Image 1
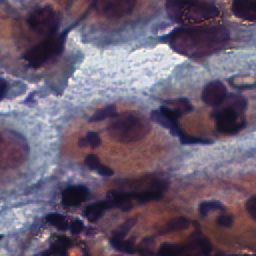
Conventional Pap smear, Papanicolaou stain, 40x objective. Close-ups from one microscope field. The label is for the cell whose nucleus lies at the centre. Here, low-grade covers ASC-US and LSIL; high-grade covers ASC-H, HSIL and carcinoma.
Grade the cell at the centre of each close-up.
Read as negative for intraepithelial lesion or malignancy (NILM).
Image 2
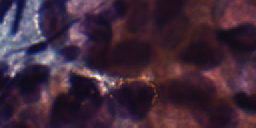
Negative for intraepithelial lesion or malignancy (NILM).
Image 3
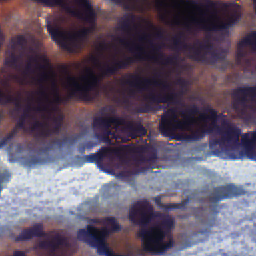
Interpretation: high-grade.
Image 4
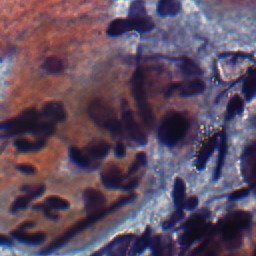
Read as negative for intraepithelial lesion or malignancy (NILM).